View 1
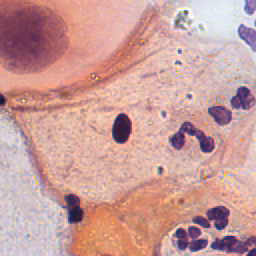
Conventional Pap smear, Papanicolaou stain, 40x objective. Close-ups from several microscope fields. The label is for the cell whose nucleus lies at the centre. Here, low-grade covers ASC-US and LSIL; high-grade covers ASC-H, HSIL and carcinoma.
Grade: NILM
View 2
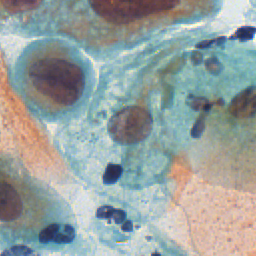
Grade: NILM
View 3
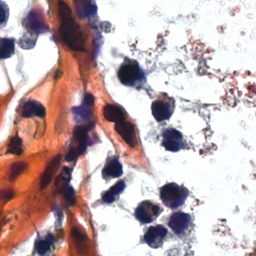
Grade: high-grade squamous abnormality (ASC-H, HSIL or carcinoma)
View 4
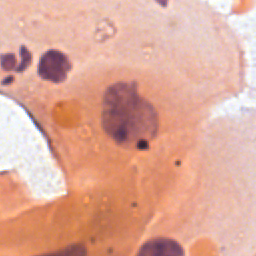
Grade: low-grade range, ASC-US to LSIL
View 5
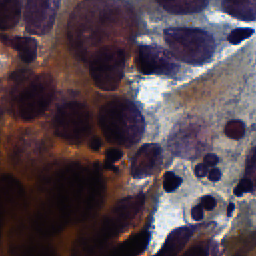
Grade: high-grade squamous abnormality (ASC-H, HSIL or carcinoma)
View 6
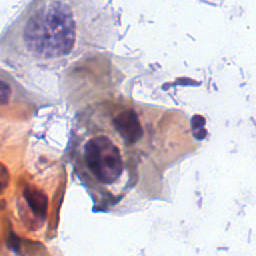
Grade: low-grade range, ASC-US to LSIL
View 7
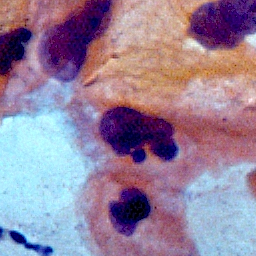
Grade: low-grade range, ASC-US to LSIL
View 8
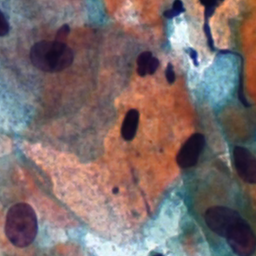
Grade: NILM